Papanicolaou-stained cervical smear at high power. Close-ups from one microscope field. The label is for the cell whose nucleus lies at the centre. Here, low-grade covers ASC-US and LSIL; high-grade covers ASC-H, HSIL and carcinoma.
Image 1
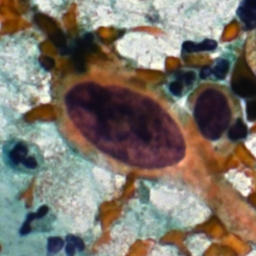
High-grade (ASC-H or worse).
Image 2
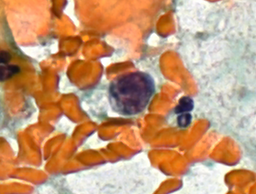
Read as high-grade (ASC-H or worse).
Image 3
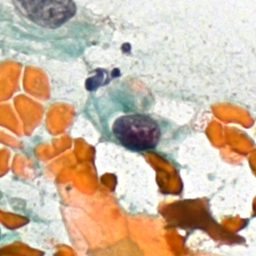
High-grade (ASC-H or worse).